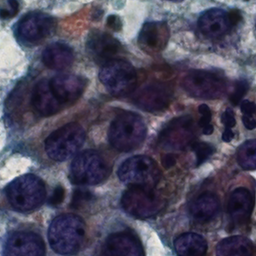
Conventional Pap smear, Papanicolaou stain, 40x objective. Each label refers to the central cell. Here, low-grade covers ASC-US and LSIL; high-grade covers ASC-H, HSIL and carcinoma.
Grade: high-grade squamous abnormality (ASC-H, HSIL or carcinoma)